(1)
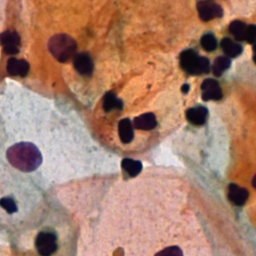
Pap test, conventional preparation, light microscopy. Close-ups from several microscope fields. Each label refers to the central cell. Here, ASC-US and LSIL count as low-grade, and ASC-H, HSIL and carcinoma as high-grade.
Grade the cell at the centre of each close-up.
Seen here: NILM.
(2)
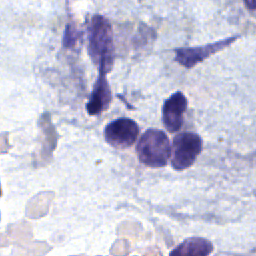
Interpretation: NILM.
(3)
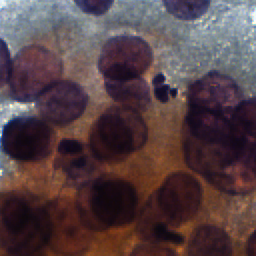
Interpretation: high-grade.